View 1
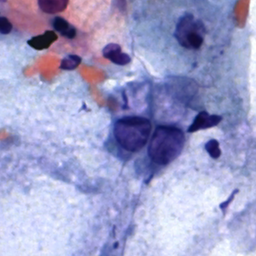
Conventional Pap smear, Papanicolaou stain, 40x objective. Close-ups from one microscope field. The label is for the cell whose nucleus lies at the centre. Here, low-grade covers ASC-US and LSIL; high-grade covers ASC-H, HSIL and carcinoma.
Classified as negative for intraepithelial lesion or malignancy (NILM).
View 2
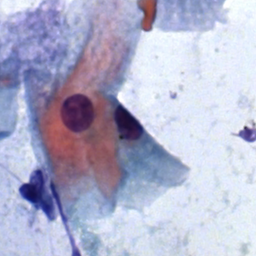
Interpretation: negative for intraepithelial lesion or malignancy (NILM).
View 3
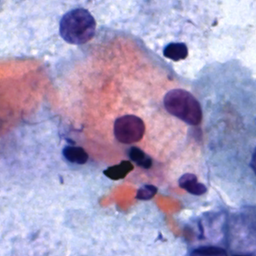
Classified as negative for intraepithelial lesion or malignancy (NILM).
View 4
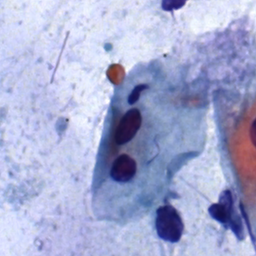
Seen here: negative for intraepithelial lesion or malignancy (NILM).